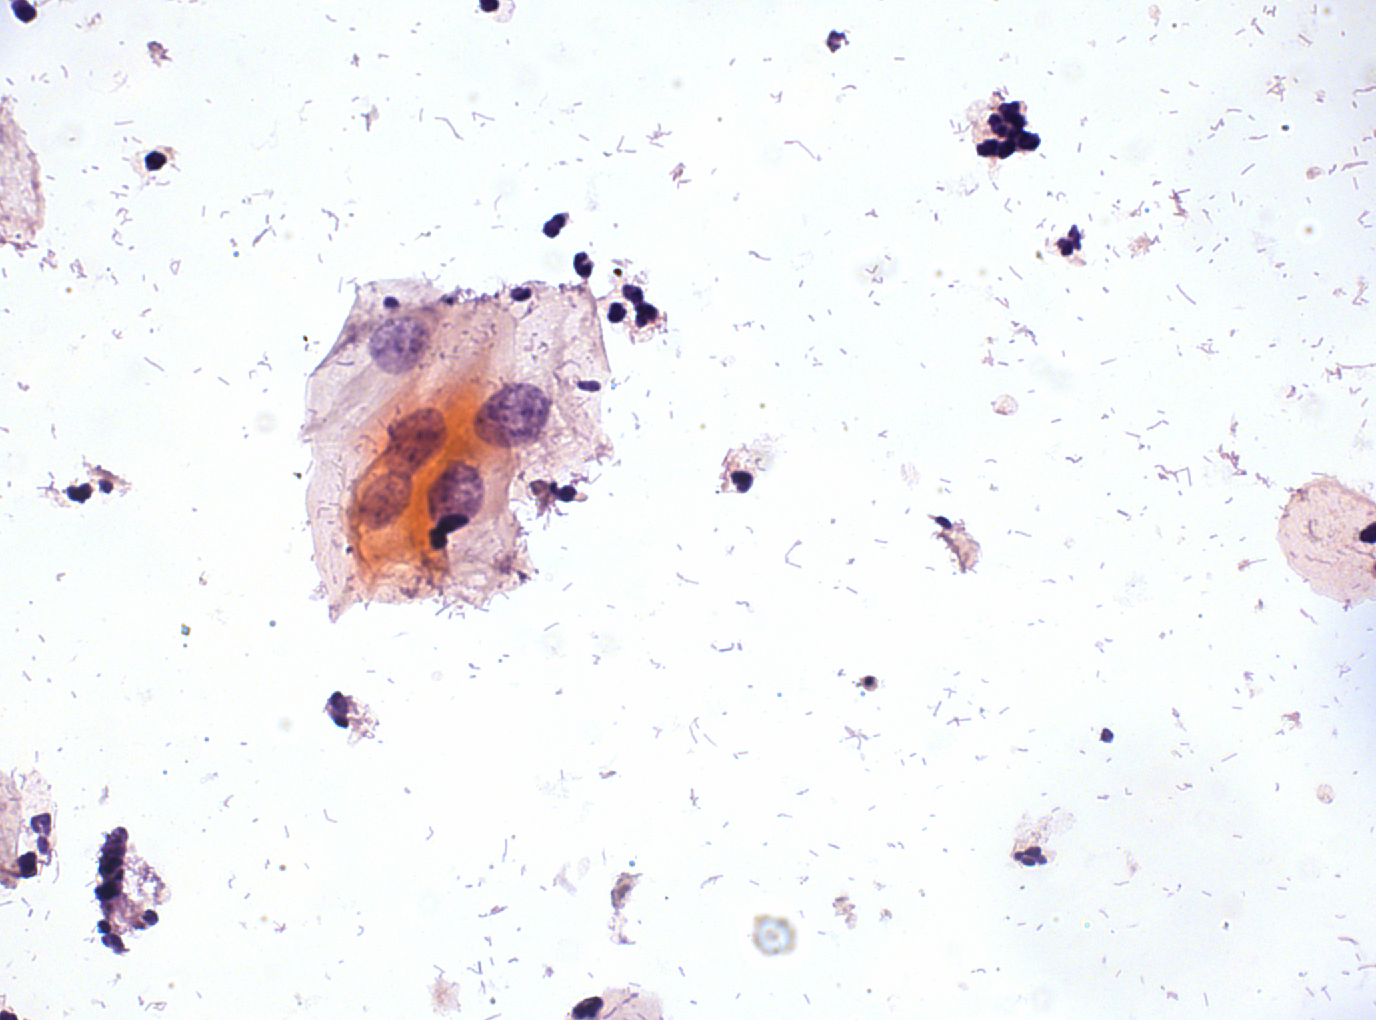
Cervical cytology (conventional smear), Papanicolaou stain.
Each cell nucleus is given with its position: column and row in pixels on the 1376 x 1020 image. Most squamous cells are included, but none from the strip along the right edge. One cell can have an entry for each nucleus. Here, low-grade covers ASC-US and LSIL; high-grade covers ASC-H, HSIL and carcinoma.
Atypical or low-grade squamous change (ASC-US or LSIL): column 392, row 339; column 520, row 416; column 416, row 435; column 462, row 492; column 380, row 499
Listed nuclei by grade: 5 low-grade.
Highest grade among these cells: low-grade range, ASC-US to LSIL.